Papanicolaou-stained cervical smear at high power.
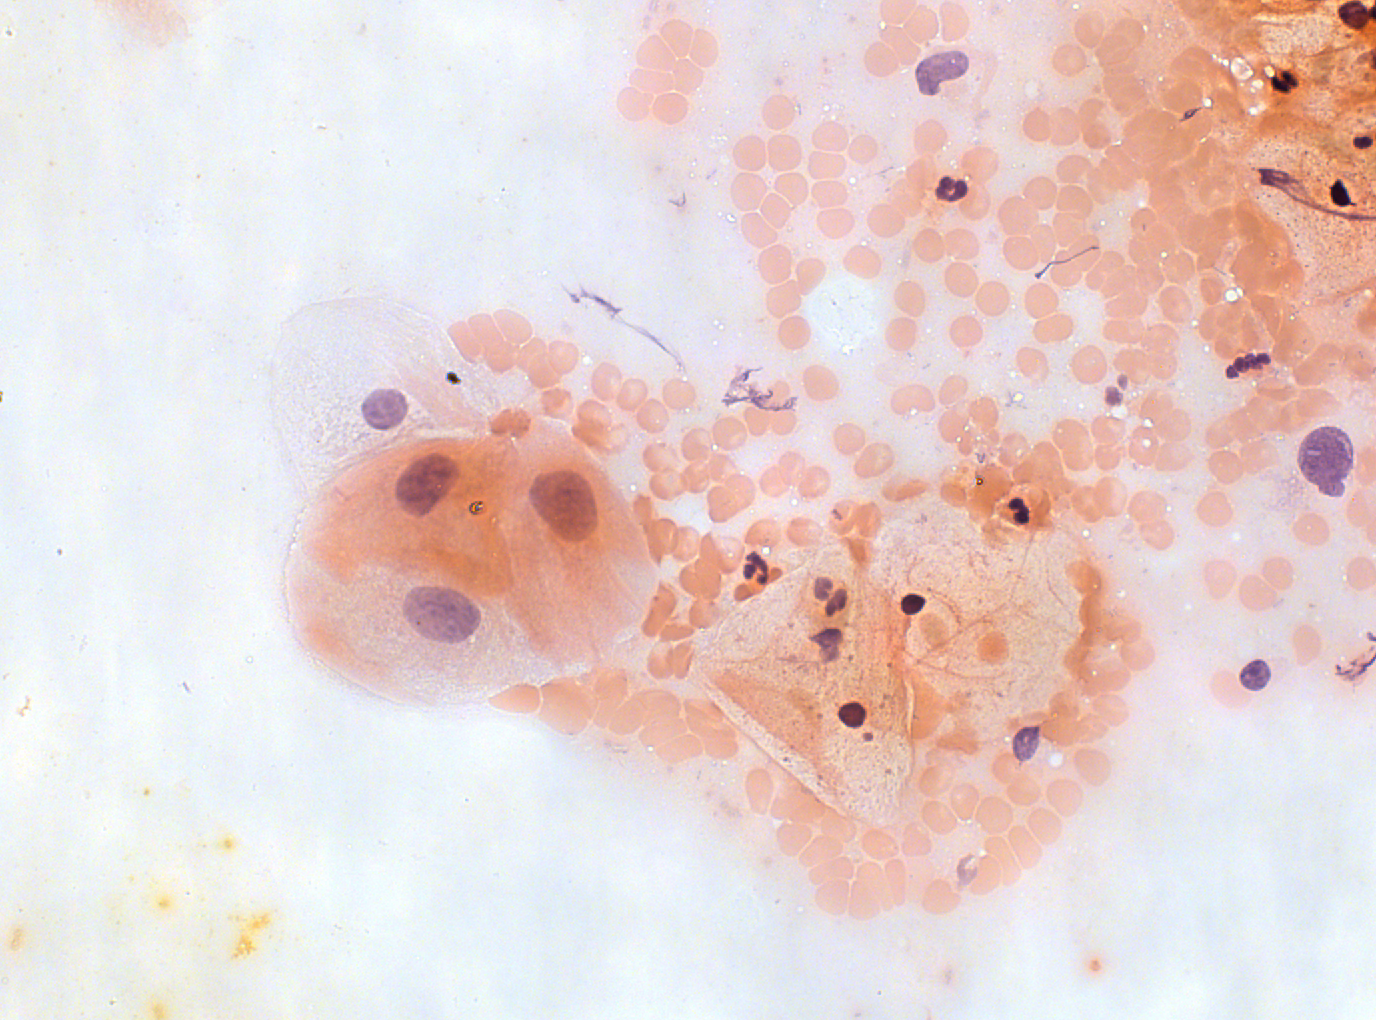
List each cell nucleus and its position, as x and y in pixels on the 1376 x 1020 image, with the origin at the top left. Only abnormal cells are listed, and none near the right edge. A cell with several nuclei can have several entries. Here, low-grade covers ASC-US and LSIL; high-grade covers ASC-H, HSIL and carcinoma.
- x=423, y=480: low-grade (ASC-US or LSIL)
- x=564, y=505: low-grade (ASC-US or LSIL)
- x=435, y=618: low-grade (ASC-US or LSIL)
Most severe finding listed: low-grade (ASC-US or LSIL).